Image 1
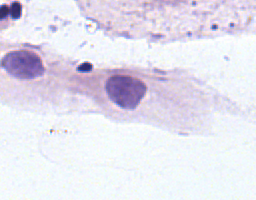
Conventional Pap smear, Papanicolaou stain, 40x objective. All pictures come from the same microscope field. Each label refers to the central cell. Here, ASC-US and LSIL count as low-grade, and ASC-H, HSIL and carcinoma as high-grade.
Classified as negative (NILM).
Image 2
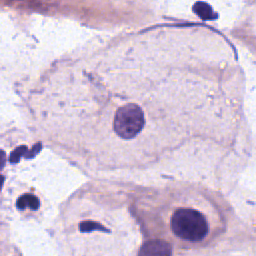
Seen here: negative (NILM).
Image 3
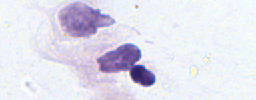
Negative (NILM).
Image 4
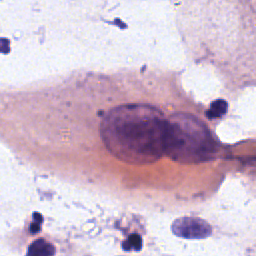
Classified as atypical or low-grade squamous change (ASC-US or LSIL).